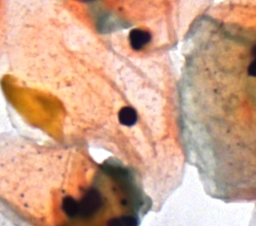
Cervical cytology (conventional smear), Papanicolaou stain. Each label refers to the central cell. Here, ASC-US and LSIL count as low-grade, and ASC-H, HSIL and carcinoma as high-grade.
NILM.